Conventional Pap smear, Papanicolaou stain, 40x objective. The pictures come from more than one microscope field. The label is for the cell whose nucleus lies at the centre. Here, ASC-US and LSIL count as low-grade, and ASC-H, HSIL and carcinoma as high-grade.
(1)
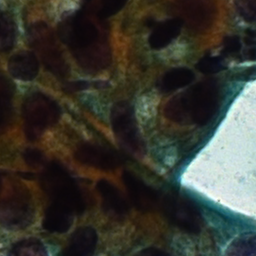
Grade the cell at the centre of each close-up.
Interpretation: high-grade range, ASC-H to squamous cell carcinoma.
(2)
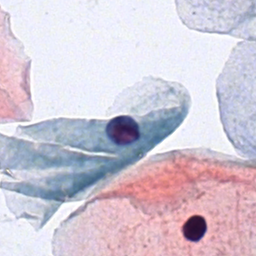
NILM.
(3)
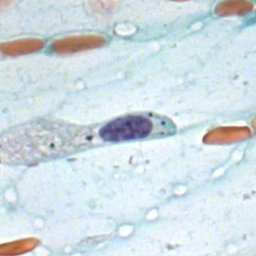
Interpretation: low-grade range, ASC-US to LSIL.
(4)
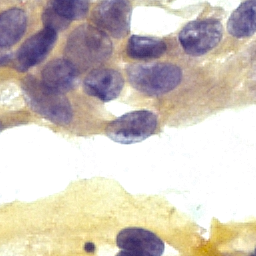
Interpretation: NILM.
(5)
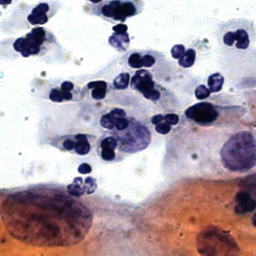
NILM.